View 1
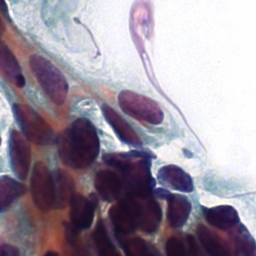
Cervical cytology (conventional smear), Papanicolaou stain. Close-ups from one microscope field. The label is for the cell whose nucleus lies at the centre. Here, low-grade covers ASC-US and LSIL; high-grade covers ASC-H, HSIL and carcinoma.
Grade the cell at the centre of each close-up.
Seen here: high-grade (ASC-H or worse).
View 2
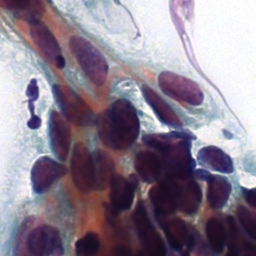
Seen here: high-grade (ASC-H or worse).
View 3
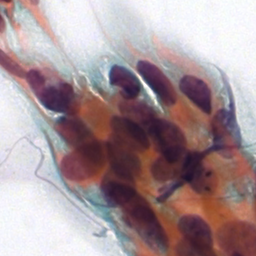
High-grade (ASC-H or worse).
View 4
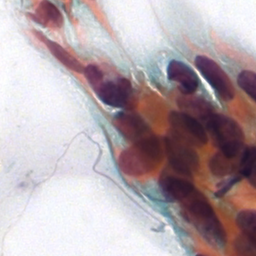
Classified as high-grade (ASC-H or worse).
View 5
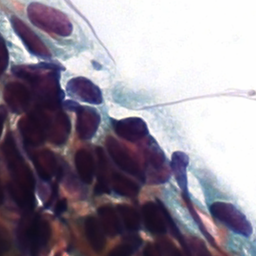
Read as high-grade (ASC-H or worse).
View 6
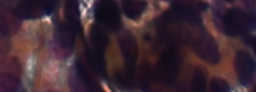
Interpretation: high-grade (ASC-H or worse).